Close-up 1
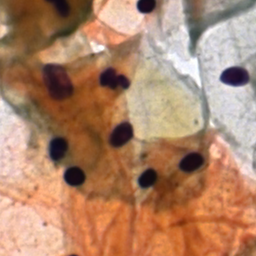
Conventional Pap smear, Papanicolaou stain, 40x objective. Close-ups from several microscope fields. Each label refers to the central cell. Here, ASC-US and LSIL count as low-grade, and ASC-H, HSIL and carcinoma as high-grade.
NILM.
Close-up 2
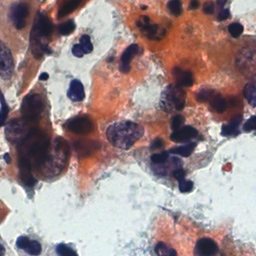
Classified as high-grade range, ASC-H to squamous cell carcinoma.